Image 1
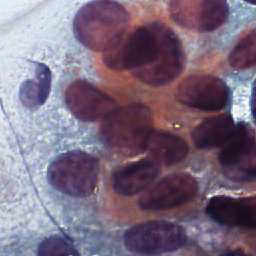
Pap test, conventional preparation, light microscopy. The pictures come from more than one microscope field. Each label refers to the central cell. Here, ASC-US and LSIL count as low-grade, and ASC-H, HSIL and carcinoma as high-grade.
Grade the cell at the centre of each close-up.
Seen here: high-grade (ASC-H or worse).
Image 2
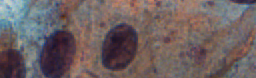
Interpretation: negative for intraepithelial lesion or malignancy (NILM).
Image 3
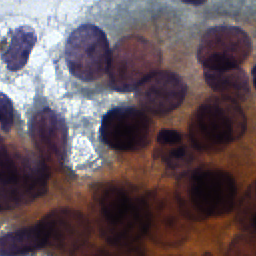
Seen here: high-grade (ASC-H or worse).